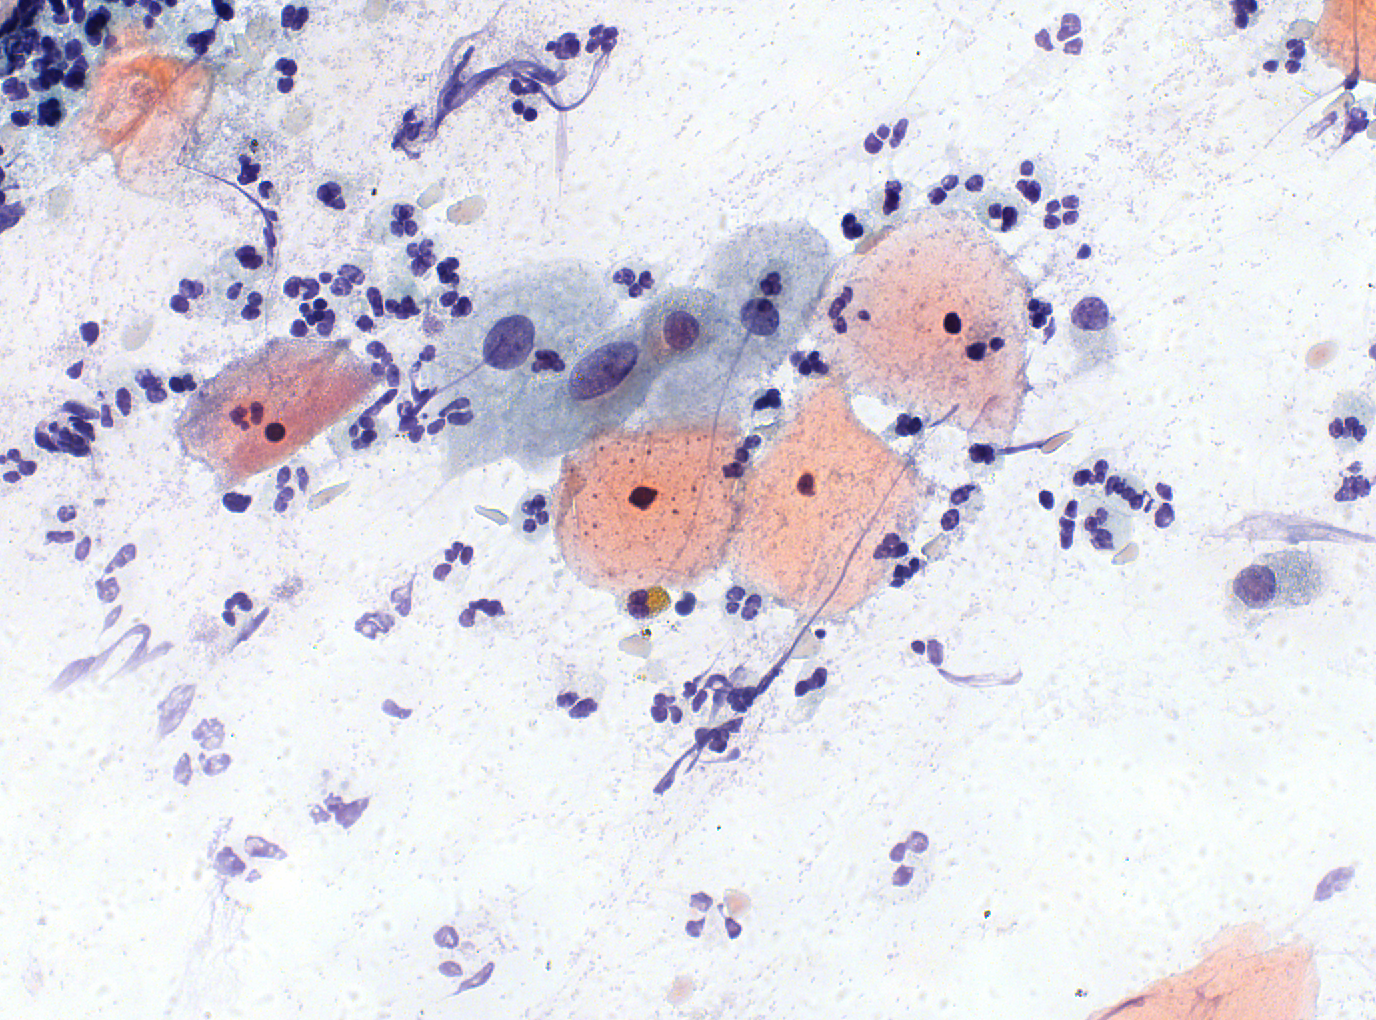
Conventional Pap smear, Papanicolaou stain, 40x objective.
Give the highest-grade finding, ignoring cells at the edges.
Low-grade (ASC-US or LSIL).
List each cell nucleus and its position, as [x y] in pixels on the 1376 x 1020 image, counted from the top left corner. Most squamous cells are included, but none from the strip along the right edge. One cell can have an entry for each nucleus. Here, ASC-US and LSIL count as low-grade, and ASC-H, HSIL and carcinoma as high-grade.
Low-grade (ASC-US or LSIL): [510 342]; [600 372]
NILM: [1095 308]; [943 323]; [759 324]; [679 332]; [275 428]; [809 484]; [652 494]
Listed nuclei by grade: 7 NILM and 2 low-grade.